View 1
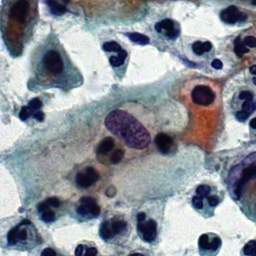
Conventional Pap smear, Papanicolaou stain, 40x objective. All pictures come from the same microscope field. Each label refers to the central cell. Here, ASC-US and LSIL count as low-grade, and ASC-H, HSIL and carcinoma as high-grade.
Grade: low-grade (ASC-US or LSIL)
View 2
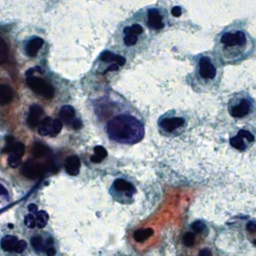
Grade: high-grade (ASC-H or worse)
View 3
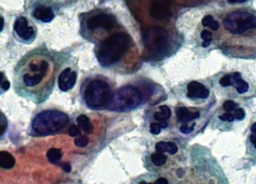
Grade: high-grade (ASC-H or worse)